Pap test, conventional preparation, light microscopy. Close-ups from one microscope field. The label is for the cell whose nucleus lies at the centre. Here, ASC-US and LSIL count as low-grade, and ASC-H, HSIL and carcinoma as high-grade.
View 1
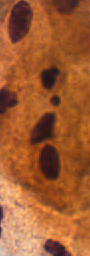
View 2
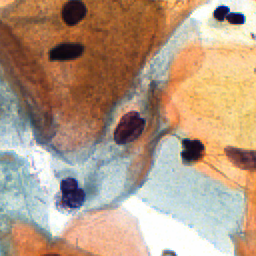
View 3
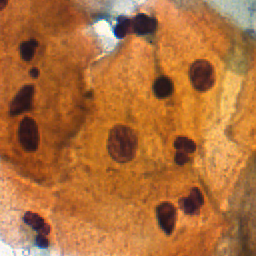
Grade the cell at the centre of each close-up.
View 1: negative for intraepithelial lesion or malignancy (NILM)
View 2: negative for intraepithelial lesion or malignancy (NILM)
View 3: negative for intraepithelial lesion or malignancy (NILM)